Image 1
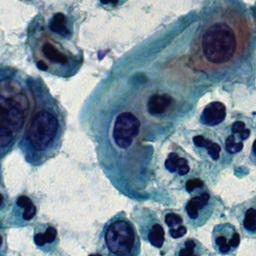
Cervical cytology (conventional smear), Papanicolaou stain.
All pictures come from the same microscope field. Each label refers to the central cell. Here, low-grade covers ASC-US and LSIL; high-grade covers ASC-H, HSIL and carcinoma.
Grade: low-grade (ASC-US or LSIL)
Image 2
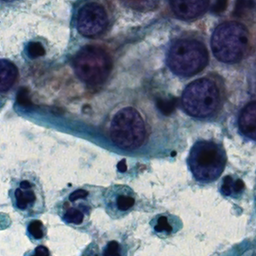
Grade: high-grade (ASC-H or worse)